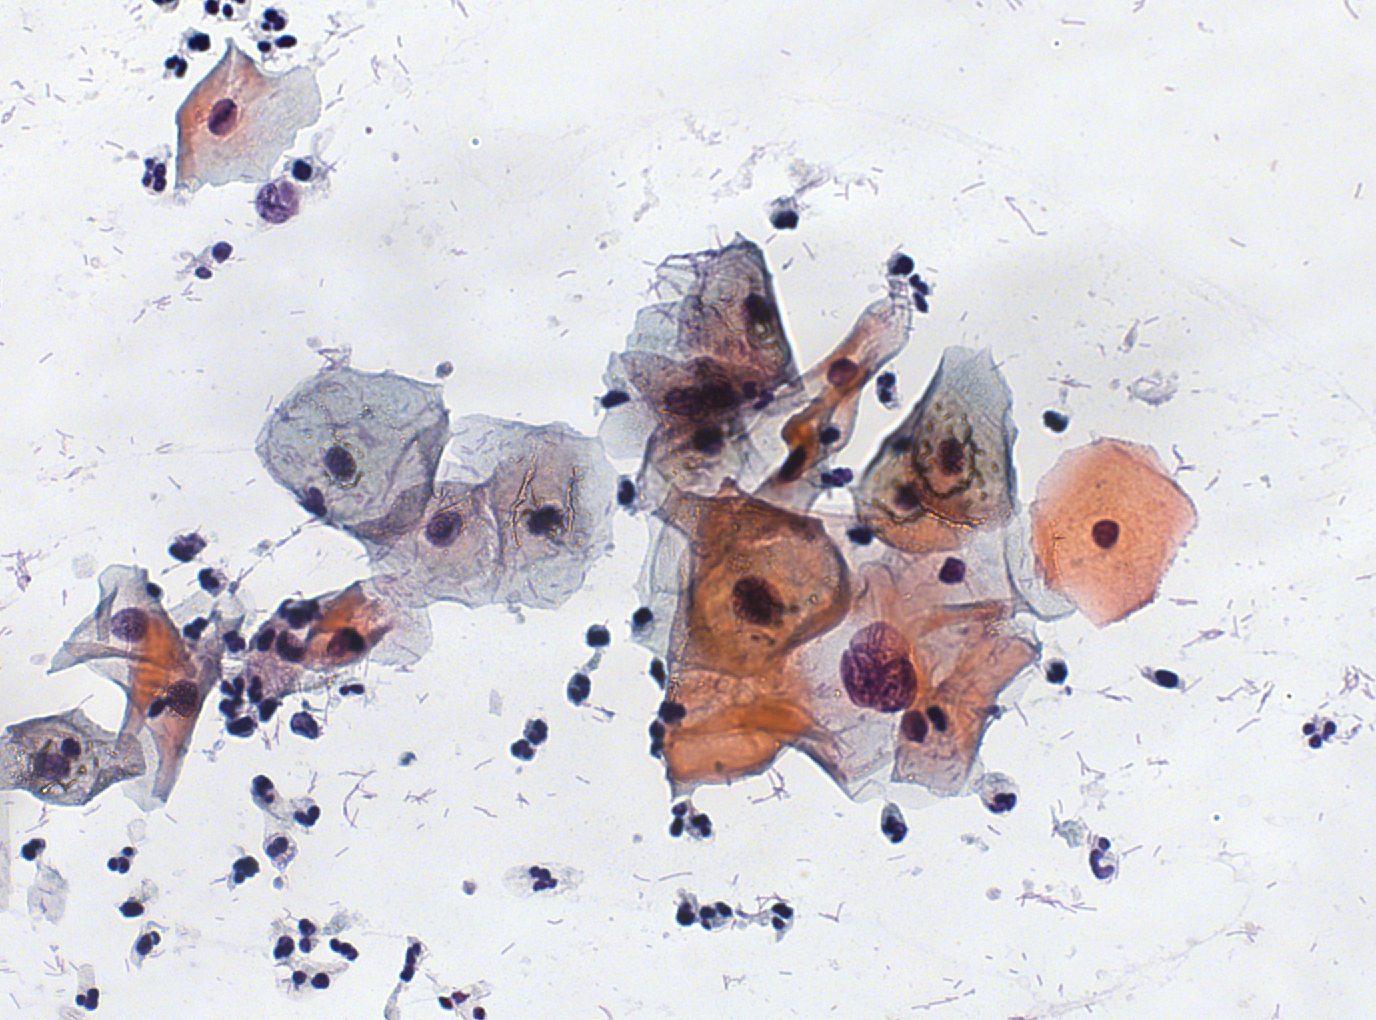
Papanicolaou-stained cervical smear at high power.
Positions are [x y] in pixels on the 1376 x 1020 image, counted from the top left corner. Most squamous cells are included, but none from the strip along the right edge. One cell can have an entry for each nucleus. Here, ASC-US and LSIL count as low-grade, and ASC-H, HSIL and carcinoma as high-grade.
Low-grade (ASC-US or LSIL): [759 605]; [879 645]; [859 672]; [898 687]
Negative for intraepithelial lesion or malignancy (NILM): [227 113]; [757 310]; [838 371]; [718 394]; [695 395]; [678 399]; [704 442]; [948 456]; [795 460]; [338 464]; [913 492]; [452 519]; [1102 526]; [950 566]; [125 614]; [348 640]; [184 694]; [920 722]; [70 747]; [57 757]
Highest grade among these cells: atypical or low-grade squamous change (ASC-US or LSIL).